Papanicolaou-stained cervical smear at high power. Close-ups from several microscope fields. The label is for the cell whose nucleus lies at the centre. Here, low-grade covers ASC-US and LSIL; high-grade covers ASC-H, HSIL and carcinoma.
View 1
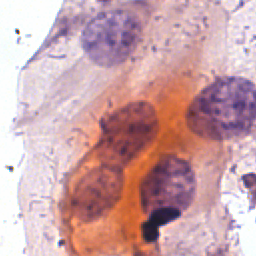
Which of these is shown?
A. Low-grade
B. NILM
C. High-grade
A. Low-grade
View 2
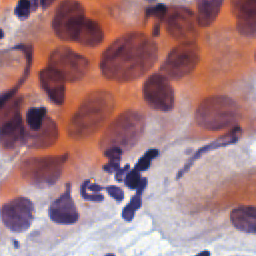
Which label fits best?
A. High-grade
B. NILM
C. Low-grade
B. NILM
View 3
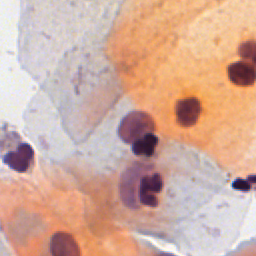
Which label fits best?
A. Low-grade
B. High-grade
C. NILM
C. NILM